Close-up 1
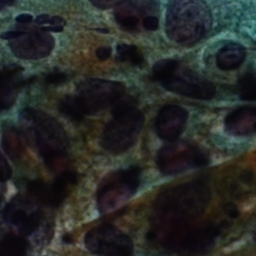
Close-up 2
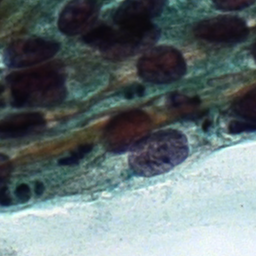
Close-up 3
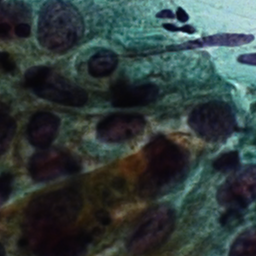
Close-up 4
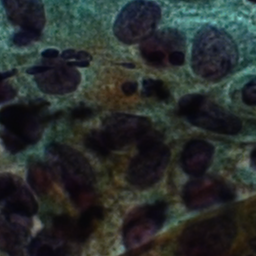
Pap test, conventional preparation, light microscopy.
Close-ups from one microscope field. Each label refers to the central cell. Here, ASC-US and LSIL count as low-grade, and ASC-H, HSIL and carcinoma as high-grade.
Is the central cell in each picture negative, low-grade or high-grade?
Close-up 1: high-grade squamous abnormality (ASC-H, HSIL or carcinoma)
Close-up 2: high-grade squamous abnormality (ASC-H, HSIL or carcinoma)
Close-up 3: high-grade squamous abnormality (ASC-H, HSIL or carcinoma)
Close-up 4: high-grade squamous abnormality (ASC-H, HSIL or carcinoma)